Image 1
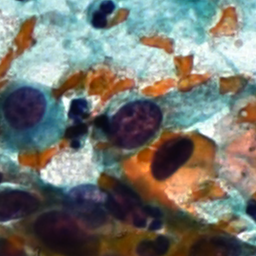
Papanicolaou-stained cervical smear at high power.
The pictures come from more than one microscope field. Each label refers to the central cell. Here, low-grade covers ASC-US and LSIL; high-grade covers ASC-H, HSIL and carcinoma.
Read as high-grade squamous abnormality (ASC-H, HSIL or carcinoma).
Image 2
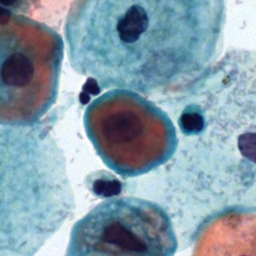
Seen here: low-grade (ASC-US or LSIL).
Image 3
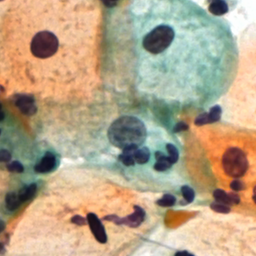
Read as negative for intraepithelial lesion or malignancy (NILM).
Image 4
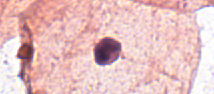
Classified as negative for intraepithelial lesion or malignancy (NILM).
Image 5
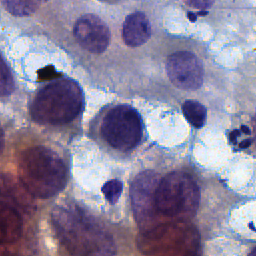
Seen here: high-grade squamous abnormality (ASC-H, HSIL or carcinoma).